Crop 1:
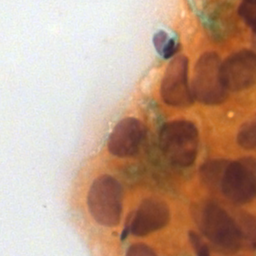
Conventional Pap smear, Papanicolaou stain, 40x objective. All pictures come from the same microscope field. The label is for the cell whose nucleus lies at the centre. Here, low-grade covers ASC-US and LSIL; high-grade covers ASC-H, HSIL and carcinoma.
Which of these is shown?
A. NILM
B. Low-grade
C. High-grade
C. High-grade
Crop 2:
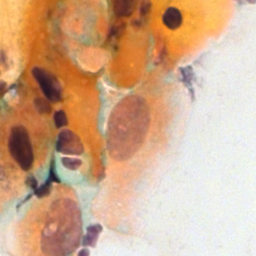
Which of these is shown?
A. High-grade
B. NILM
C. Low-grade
A. High-grade